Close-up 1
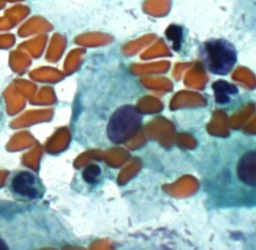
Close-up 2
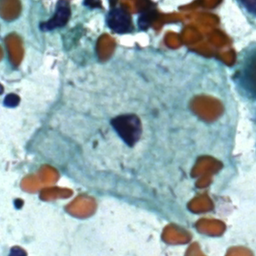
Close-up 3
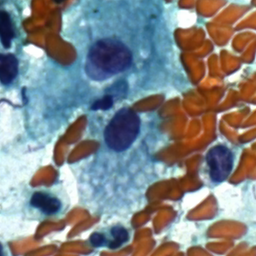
Cervical cytology (conventional smear), Papanicolaou stain.
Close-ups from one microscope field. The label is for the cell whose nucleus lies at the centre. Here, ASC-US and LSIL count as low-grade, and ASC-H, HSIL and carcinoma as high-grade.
Close-up 1: NILM
Close-up 2: NILM
Close-up 3: NILM